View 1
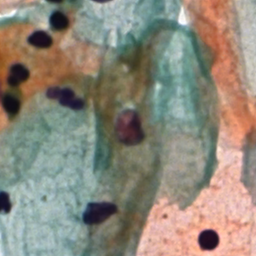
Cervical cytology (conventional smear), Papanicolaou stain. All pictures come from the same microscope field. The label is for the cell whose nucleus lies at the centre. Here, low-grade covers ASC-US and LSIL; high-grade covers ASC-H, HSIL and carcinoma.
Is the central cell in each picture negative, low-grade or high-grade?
Read as negative for intraepithelial lesion or malignancy (NILM).
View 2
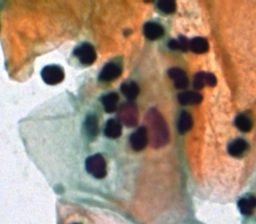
Classified as negative for intraepithelial lesion or malignancy (NILM).
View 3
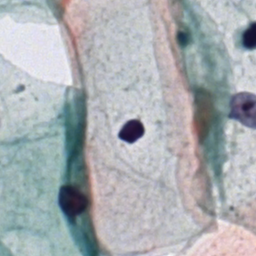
Read as negative for intraepithelial lesion or malignancy (NILM).